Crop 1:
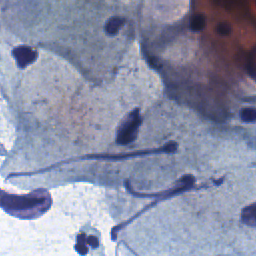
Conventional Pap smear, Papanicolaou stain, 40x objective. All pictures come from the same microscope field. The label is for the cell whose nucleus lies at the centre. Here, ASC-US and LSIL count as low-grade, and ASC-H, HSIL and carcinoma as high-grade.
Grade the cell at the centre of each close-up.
Seen here: negative for intraepithelial lesion or malignancy (NILM).
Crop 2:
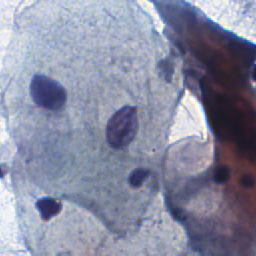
Read as negative for intraepithelial lesion or malignancy (NILM).
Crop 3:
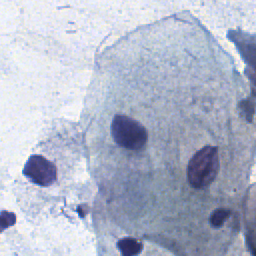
Read as negative for intraepithelial lesion or malignancy (NILM).
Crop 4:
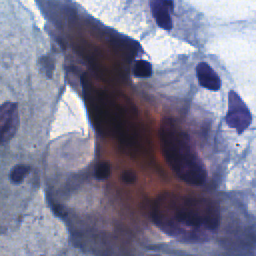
Low-grade range, ASC-US to LSIL.
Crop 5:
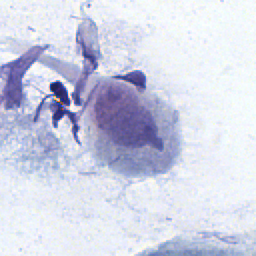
Classified as low-grade range, ASC-US to LSIL.
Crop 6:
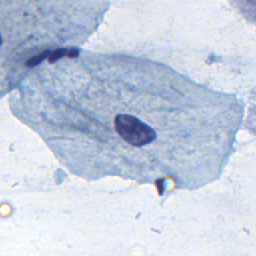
Seen here: negative for intraepithelial lesion or malignancy (NILM).
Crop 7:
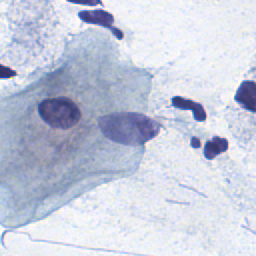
Read as negative for intraepithelial lesion or malignancy (NILM).